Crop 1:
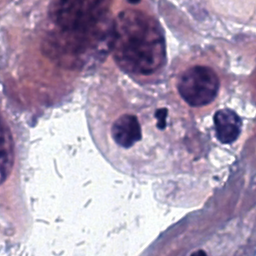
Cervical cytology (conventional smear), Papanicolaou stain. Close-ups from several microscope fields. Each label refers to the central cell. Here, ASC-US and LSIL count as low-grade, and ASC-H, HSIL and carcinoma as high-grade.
Grade: low-grade
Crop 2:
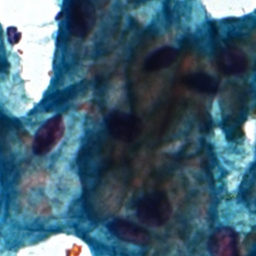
Grade: negative for intraepithelial lesion or malignancy (NILM)
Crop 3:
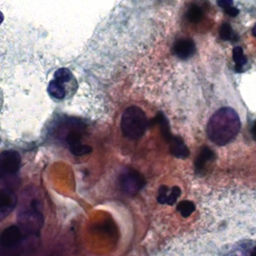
Grade: high-grade
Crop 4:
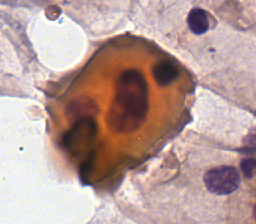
Grade: low-grade
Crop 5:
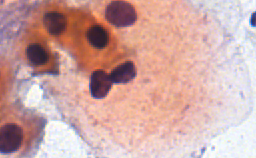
Grade: negative for intraepithelial lesion or malignancy (NILM)
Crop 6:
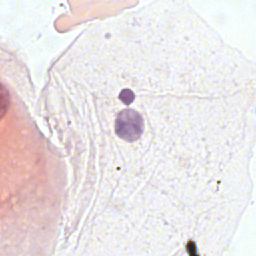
Grade: negative for intraepithelial lesion or malignancy (NILM)
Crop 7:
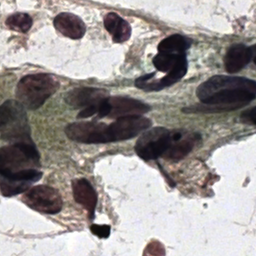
Grade: high-grade
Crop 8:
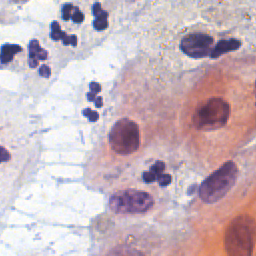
Grade: negative for intraepithelial lesion or malignancy (NILM)